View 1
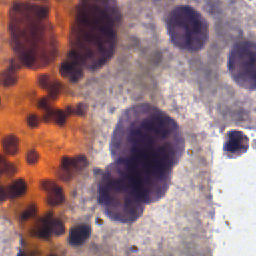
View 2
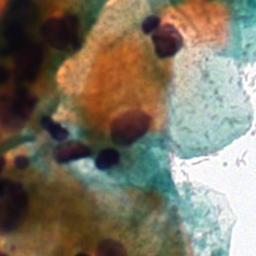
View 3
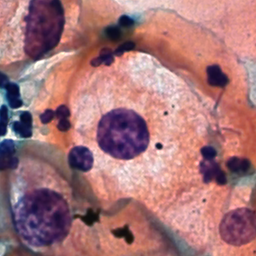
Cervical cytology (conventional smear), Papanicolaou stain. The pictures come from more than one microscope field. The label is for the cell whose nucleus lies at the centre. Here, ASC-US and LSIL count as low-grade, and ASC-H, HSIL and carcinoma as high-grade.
View 1: low-grade range, ASC-US to LSIL
View 2: negative (NILM)
View 3: low-grade range, ASC-US to LSIL